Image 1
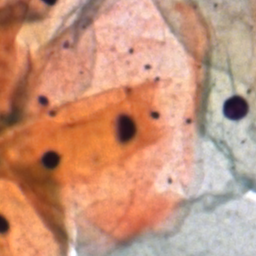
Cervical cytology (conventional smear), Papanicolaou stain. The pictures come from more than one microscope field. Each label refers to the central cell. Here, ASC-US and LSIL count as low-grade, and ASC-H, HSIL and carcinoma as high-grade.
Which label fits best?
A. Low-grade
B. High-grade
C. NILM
C. NILM
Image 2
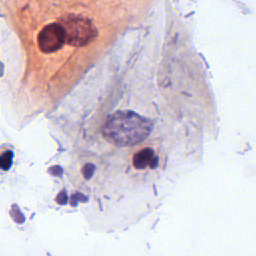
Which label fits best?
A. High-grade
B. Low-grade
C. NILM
B. Low-grade